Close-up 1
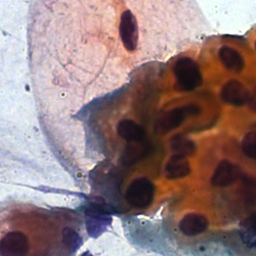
Cervical cytology (conventional smear), Papanicolaou stain.
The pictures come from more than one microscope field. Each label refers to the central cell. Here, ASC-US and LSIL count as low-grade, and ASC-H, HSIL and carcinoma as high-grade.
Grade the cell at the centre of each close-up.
Atypical or low-grade squamous change (ASC-US or LSIL).
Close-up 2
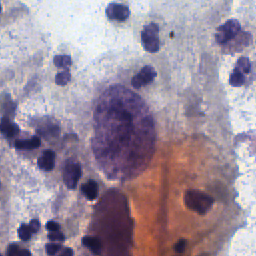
Interpretation: atypical or low-grade squamous change (ASC-US or LSIL).
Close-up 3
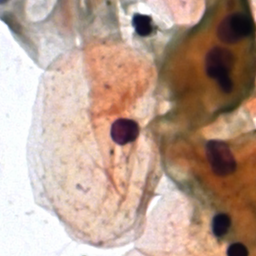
Negative for intraepithelial lesion or malignancy (NILM).
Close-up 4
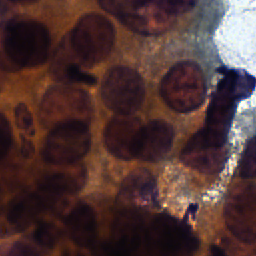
Classified as high-grade squamous abnormality (ASC-H, HSIL or carcinoma).